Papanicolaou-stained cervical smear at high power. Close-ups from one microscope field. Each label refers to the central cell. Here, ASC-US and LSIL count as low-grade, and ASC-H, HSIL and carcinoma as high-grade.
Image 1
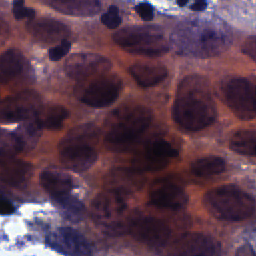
Interpretation: high-grade range, ASC-H to squamous cell carcinoma.
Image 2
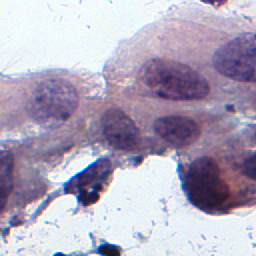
Interpretation: high-grade range, ASC-H to squamous cell carcinoma.
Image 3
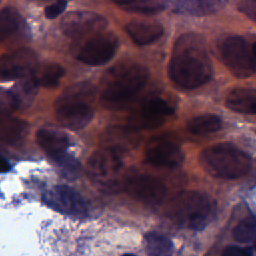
Seen here: high-grade range, ASC-H to squamous cell carcinoma.